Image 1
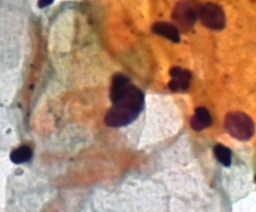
Pap test, conventional preparation, light microscopy.
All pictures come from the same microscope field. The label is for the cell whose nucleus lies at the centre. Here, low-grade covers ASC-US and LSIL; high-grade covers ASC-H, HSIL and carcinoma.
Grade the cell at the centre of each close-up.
Classified as NILM.
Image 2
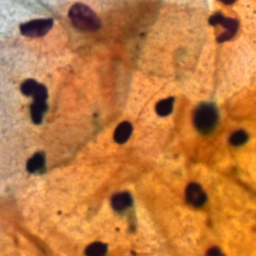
Seen here: NILM.
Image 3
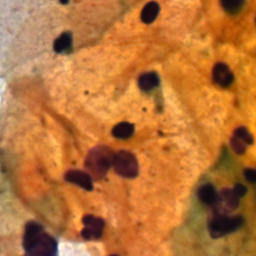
NILM.
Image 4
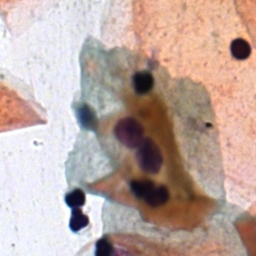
Read as NILM.